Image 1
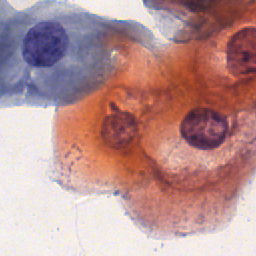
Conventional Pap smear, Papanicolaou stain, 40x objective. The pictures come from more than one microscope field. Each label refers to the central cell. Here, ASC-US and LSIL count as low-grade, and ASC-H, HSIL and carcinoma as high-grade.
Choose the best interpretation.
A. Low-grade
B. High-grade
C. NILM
A. Low-grade
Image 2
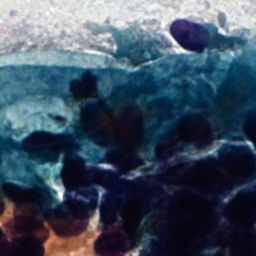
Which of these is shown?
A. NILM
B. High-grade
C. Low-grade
B. High-grade
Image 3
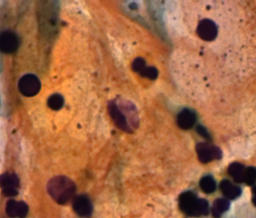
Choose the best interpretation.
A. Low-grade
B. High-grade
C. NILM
C. NILM